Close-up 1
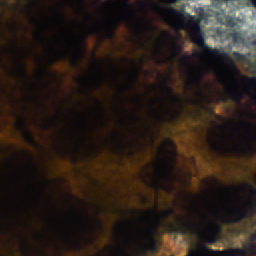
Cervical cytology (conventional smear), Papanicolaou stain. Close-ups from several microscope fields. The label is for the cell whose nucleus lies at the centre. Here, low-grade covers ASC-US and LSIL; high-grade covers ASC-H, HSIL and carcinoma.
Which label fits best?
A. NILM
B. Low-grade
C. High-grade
C. High-grade
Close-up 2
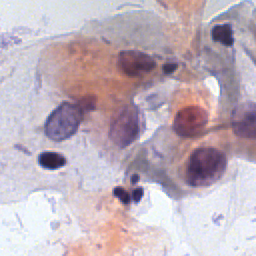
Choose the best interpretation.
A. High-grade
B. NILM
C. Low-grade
C. Low-grade
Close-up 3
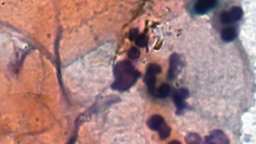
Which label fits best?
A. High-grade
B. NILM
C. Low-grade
B. NILM